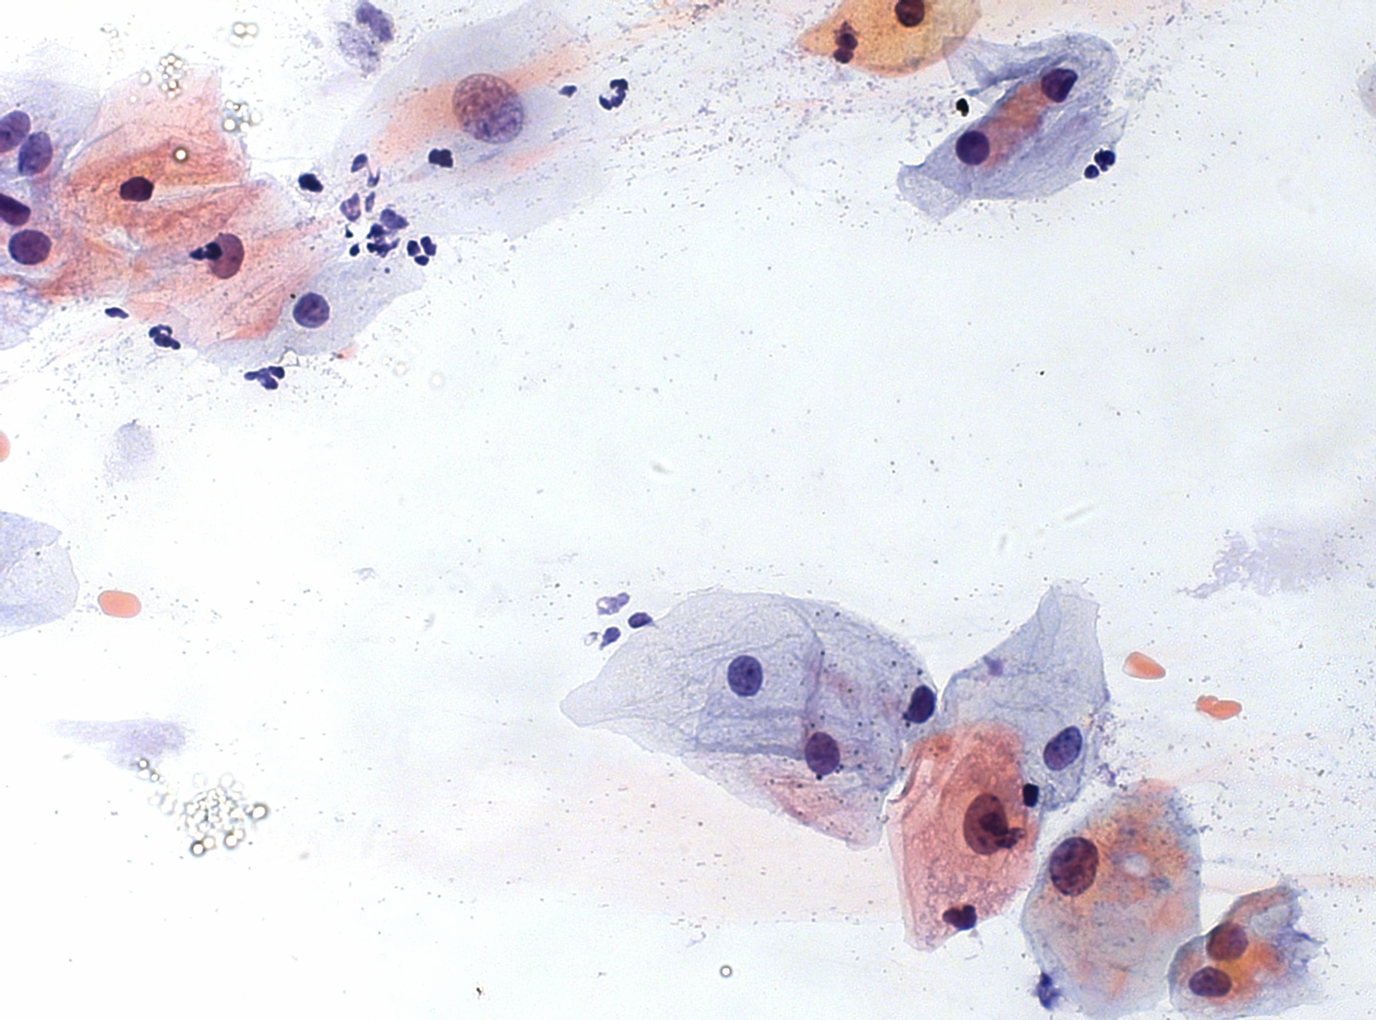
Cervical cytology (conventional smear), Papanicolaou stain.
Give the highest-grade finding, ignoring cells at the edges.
Low-grade range, ASC-US to LSIL.
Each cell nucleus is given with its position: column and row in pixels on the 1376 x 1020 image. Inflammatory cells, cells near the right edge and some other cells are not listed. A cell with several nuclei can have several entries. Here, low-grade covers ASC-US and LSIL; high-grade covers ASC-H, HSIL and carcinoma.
NILM at column 915, row 10
NILM at column 1055, row 82
Low-grade at column 492, row 108
NILM at column 9, row 133
NILM at column 978, row 142
NILM at column 38, row 156
NILM at column 138, row 183
NILM at column 30, row 243
NILM at column 228, row 247
NILM at column 315, row 307
NILM at column 744, row 671
NILM at column 915, row 706
NILM at column 1064, row 750
NILM at column 820, row 752
Low-grade at column 987, row 823
Low-grade at column 1074, row 866
NILM at column 1234, row 937
NILM at column 1209, row 980
Listed nuclei by grade: 15 NILM and 3 low-grade.